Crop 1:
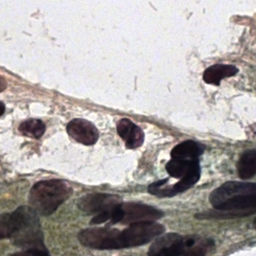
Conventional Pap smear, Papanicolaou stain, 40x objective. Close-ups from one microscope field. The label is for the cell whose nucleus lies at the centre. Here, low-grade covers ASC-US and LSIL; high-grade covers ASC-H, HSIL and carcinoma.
Grade: high-grade squamous abnormality (ASC-H, HSIL or carcinoma)
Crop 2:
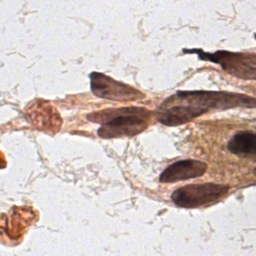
Grade: high-grade squamous abnormality (ASC-H, HSIL or carcinoma)
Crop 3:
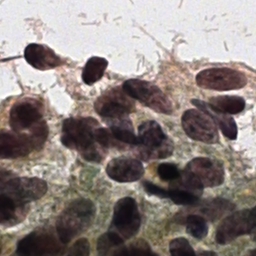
Grade: high-grade squamous abnormality (ASC-H, HSIL or carcinoma)
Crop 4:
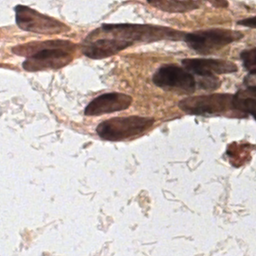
Grade: high-grade squamous abnormality (ASC-H, HSIL or carcinoma)
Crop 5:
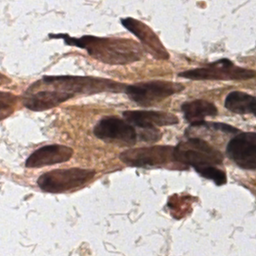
Grade: high-grade squamous abnormality (ASC-H, HSIL or carcinoma)